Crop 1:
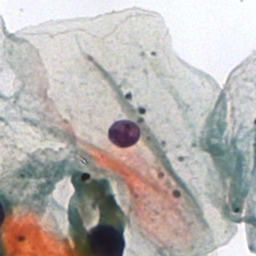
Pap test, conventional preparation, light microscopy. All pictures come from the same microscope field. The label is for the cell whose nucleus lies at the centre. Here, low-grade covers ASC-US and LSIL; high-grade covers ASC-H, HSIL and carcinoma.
{"grade": "NILM"}
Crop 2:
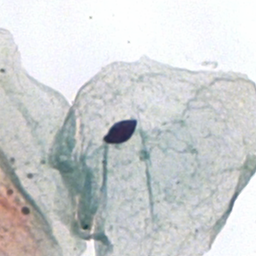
{"grade": "NILM"}
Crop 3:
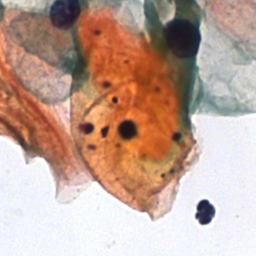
{"grade": "NILM"}